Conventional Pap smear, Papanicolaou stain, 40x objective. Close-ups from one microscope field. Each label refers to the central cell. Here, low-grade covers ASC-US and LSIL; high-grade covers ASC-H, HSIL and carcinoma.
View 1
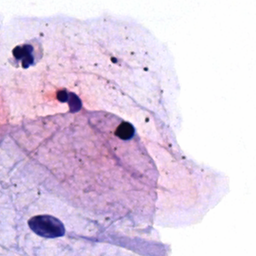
Interpretation: NILM.
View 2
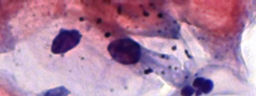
NILM.
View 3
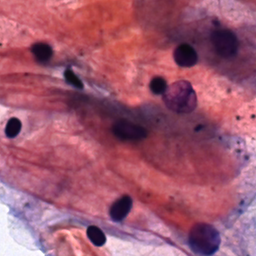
Read as NILM.
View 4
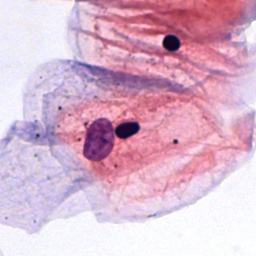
Seen here: NILM.
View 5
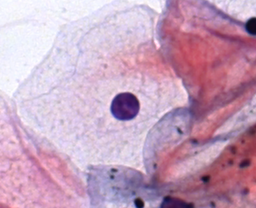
Read as NILM.